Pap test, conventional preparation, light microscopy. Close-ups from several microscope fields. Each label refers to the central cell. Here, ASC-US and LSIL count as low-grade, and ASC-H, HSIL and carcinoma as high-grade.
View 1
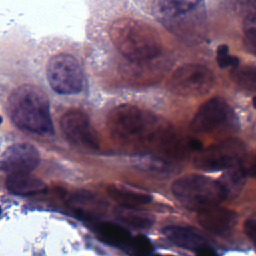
Seen here: high-grade.
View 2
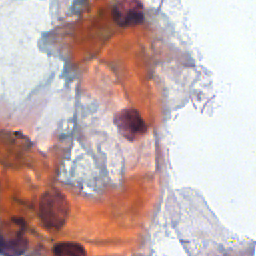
Interpretation: negative (NILM).